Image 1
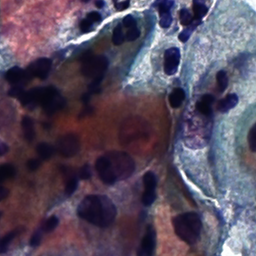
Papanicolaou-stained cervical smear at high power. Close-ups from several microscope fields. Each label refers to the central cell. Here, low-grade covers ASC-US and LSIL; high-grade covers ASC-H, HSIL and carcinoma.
Grade: NILM
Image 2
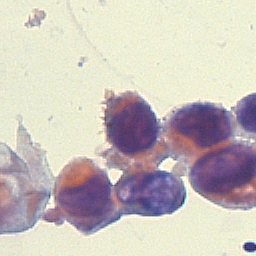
Grade: high-grade
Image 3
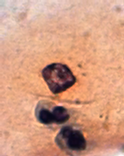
Grade: low-grade (ASC-US or LSIL)
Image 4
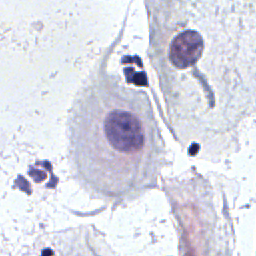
Grade: NILM
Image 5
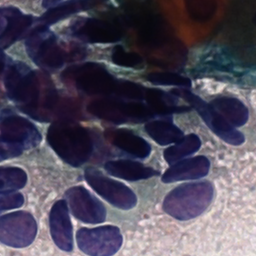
Grade: high-grade
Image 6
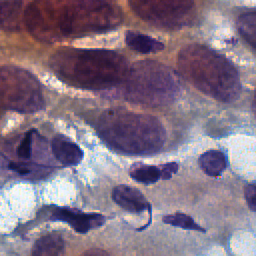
Grade: high-grade
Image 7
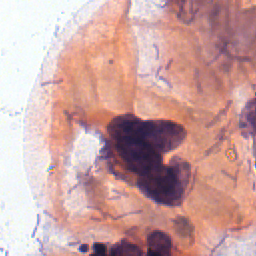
Grade: low-grade (ASC-US or LSIL)
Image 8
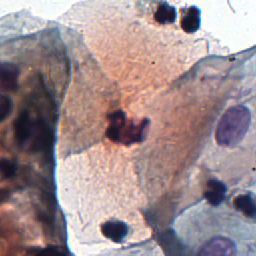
Grade: low-grade (ASC-US or LSIL)